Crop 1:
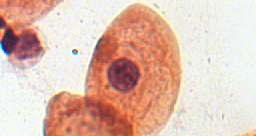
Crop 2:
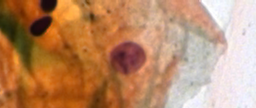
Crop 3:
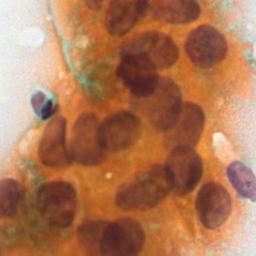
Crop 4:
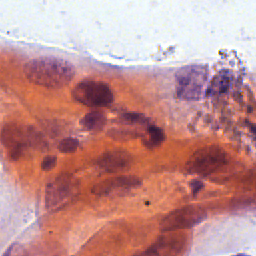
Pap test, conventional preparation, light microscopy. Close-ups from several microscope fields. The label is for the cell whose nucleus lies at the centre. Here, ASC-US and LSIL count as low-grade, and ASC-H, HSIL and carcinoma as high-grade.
Crop 1: negative for intraepithelial lesion or malignancy (NILM)
Crop 2: negative for intraepithelial lesion or malignancy (NILM)
Crop 3: high-grade (ASC-H or worse)
Crop 4: atypical or low-grade squamous change (ASC-US or LSIL)